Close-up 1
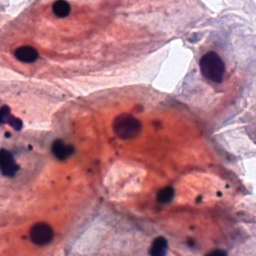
Pap test, conventional preparation, light microscopy.
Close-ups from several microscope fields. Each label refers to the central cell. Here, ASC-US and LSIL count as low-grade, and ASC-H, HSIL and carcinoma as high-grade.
Grade: NILM
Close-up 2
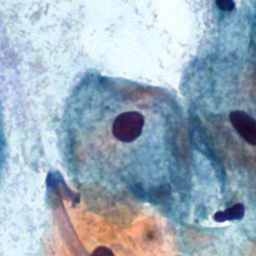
Grade: NILM
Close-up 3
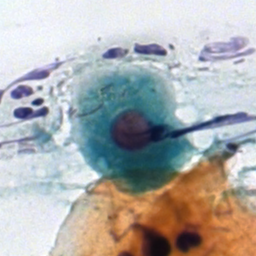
Grade: NILM
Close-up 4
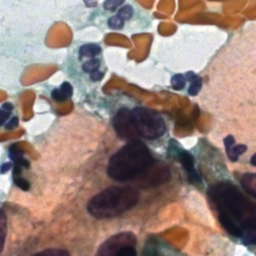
Grade: high-grade range, ASC-H to squamous cell carcinoma
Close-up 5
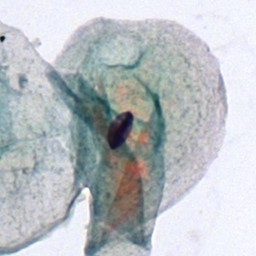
Grade: NILM
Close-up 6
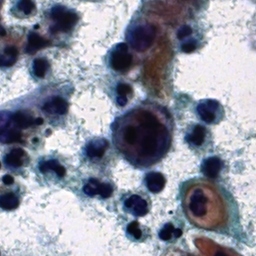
Grade: high-grade range, ASC-H to squamous cell carcinoma
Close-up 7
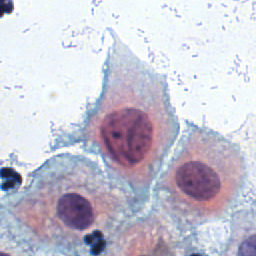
Grade: low-grade
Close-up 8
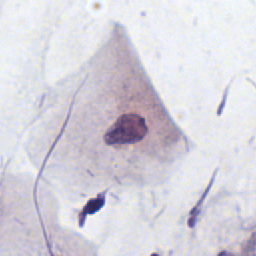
Grade: NILM